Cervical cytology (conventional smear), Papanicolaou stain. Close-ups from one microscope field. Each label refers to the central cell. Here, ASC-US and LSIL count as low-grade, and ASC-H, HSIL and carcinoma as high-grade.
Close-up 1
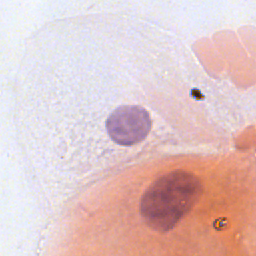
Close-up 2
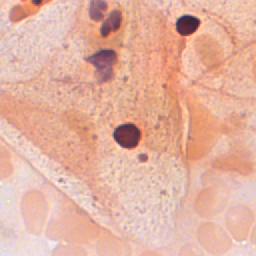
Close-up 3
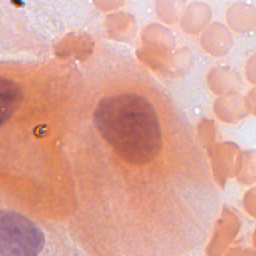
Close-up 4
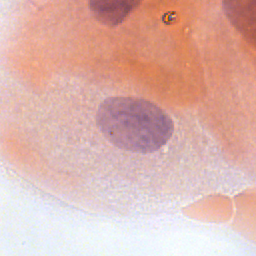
Close-up 1: negative for intraepithelial lesion or malignancy (NILM)
Close-up 2: negative for intraepithelial lesion or malignancy (NILM)
Close-up 3: low-grade (ASC-US or LSIL)
Close-up 4: low-grade (ASC-US or LSIL)